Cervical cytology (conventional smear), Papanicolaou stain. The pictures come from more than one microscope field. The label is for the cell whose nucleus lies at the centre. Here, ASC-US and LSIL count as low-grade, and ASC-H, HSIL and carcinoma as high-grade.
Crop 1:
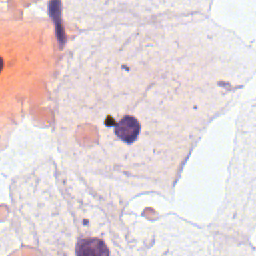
Read as negative (NILM).
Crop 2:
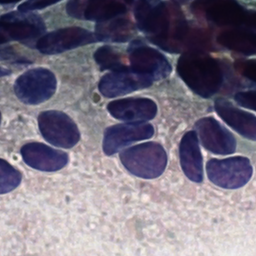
Seen here: high-grade squamous abnormality (ASC-H, HSIL or carcinoma).
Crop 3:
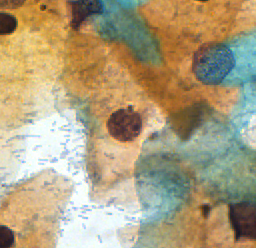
Interpretation: negative (NILM).
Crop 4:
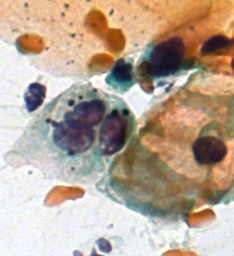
Seen here: high-grade squamous abnormality (ASC-H, HSIL or carcinoma).